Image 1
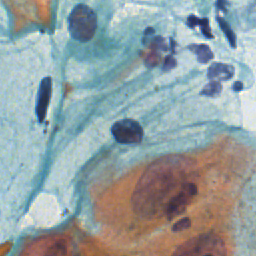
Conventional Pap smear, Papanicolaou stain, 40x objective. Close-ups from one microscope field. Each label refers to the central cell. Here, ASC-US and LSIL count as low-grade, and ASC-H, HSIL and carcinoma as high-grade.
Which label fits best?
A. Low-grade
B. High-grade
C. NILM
C. NILM
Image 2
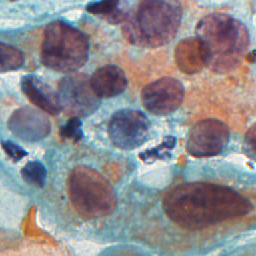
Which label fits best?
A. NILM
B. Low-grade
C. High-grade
C. High-grade